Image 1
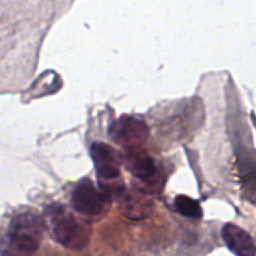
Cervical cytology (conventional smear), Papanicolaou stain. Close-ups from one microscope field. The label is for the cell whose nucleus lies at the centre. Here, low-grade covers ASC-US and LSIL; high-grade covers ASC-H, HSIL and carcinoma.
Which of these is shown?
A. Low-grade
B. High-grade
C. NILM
C. NILM
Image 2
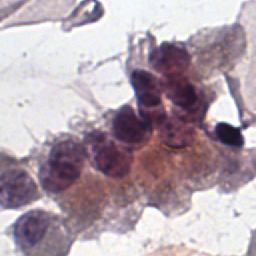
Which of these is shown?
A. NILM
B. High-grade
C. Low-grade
A. NILM